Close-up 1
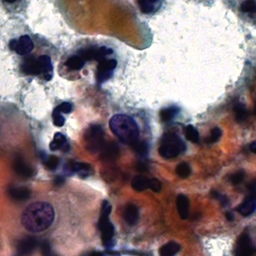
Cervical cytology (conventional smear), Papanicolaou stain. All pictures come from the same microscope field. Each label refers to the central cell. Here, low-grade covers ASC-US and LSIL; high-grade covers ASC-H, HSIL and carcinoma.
Classified as high-grade (ASC-H or worse).
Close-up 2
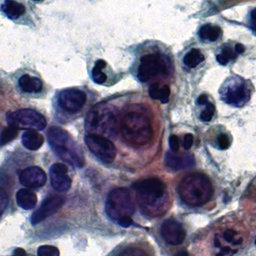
Read as high-grade (ASC-H or worse).
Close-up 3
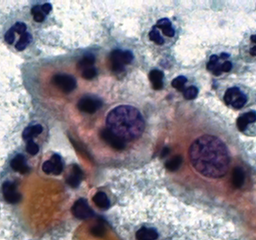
Seen here: low-grade range, ASC-US to LSIL.
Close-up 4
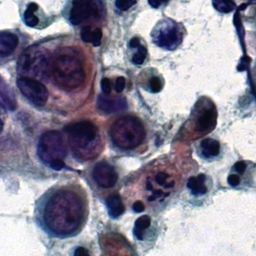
Read as high-grade (ASC-H or worse).
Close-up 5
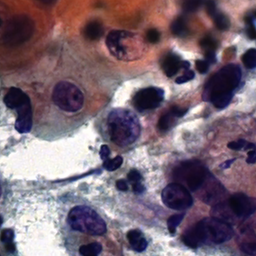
Read as high-grade (ASC-H or worse).
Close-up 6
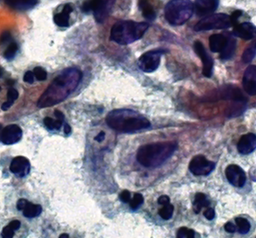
Interpretation: high-grade (ASC-H or worse).